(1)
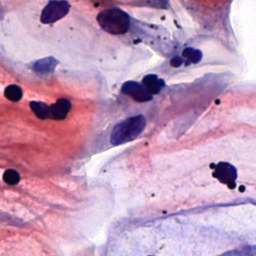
Conventional Pap smear, Papanicolaou stain, 40x objective.
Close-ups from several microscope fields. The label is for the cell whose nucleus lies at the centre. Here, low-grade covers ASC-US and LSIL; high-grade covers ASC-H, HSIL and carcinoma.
{"grade": "NILM"}
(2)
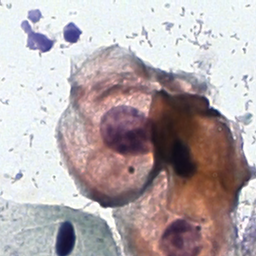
{"grade": "low-grade"}
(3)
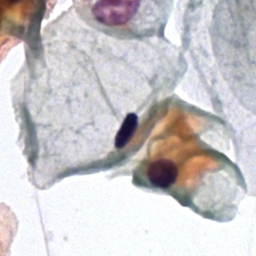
{"grade": "NILM"}
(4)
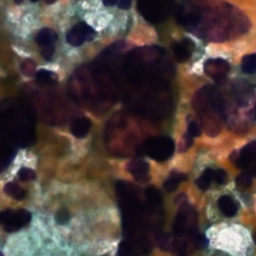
{"grade": "high-grade"}